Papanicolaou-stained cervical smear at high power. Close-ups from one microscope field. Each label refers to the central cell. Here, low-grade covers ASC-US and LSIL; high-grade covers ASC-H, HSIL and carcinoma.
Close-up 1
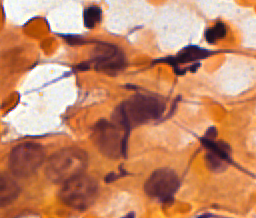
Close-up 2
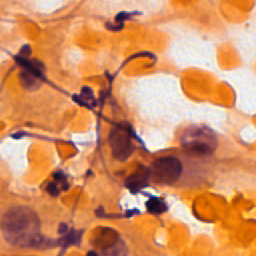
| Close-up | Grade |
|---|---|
| 1 | negative for intraepithelial lesion or malignancy (NILM) |
| 2 | negative for intraepithelial lesion or malignancy (NILM) |